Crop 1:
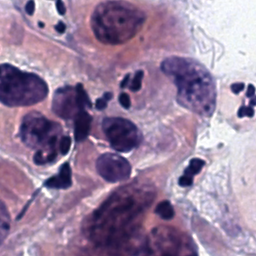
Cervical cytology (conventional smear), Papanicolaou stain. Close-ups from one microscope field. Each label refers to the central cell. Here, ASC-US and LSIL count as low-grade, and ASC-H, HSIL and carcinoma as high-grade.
Seen here: low-grade range, ASC-US to LSIL.
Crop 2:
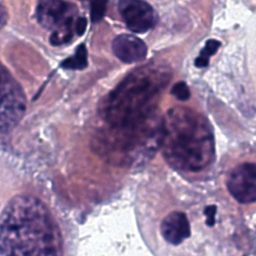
Classified as low-grade range, ASC-US to LSIL.
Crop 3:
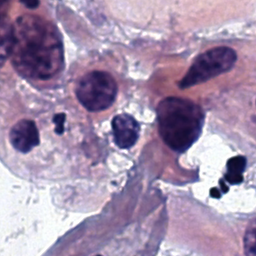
Low-grade range, ASC-US to LSIL.
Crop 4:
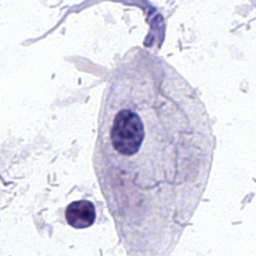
Seen here: negative (NILM).
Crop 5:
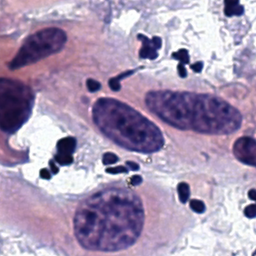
Low-grade range, ASC-US to LSIL.